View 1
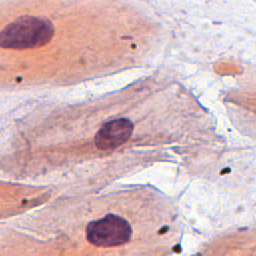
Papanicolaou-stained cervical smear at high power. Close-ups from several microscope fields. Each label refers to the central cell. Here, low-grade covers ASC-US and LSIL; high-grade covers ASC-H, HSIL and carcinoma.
Seen here: negative for intraepithelial lesion or malignancy (NILM).
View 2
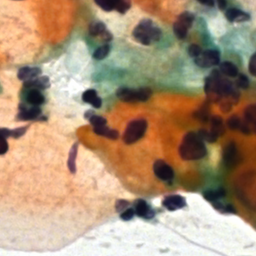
Seen here: negative for intraepithelial lesion or malignancy (NILM).
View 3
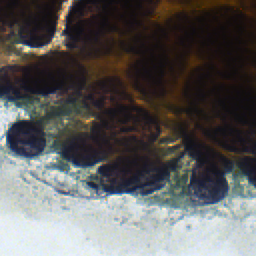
Interpretation: high-grade squamous abnormality (ASC-H, HSIL or carcinoma).
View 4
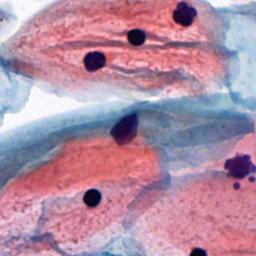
Classified as negative for intraepithelial lesion or malignancy (NILM).
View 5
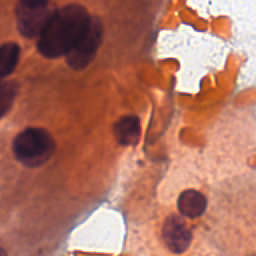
Seen here: negative for intraepithelial lesion or malignancy (NILM).